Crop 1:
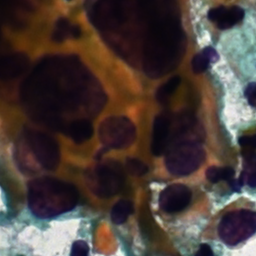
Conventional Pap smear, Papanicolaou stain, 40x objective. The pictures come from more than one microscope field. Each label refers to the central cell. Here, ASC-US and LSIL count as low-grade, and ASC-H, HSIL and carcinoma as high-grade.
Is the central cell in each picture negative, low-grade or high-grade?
Seen here: high-grade (ASC-H or worse).
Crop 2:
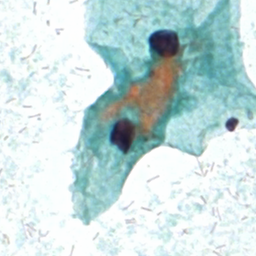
Read as negative (NILM).